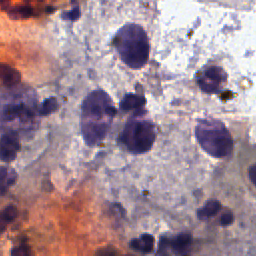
Conventional Pap smear, Papanicolaou stain, 40x objective.
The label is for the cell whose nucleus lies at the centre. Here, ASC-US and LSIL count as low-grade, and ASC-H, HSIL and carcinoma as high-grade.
Grade: NILM